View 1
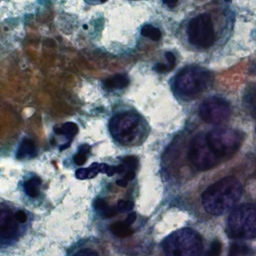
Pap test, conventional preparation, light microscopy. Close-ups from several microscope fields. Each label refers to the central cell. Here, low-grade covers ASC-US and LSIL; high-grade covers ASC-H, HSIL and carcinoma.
Grade: high-grade
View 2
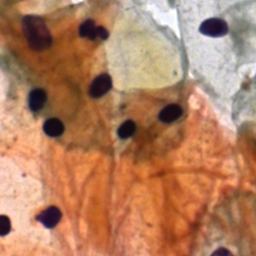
Grade: negative for intraepithelial lesion or malignancy (NILM)
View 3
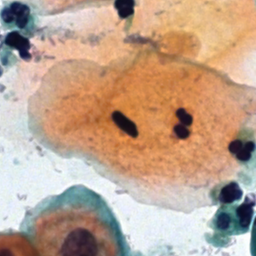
Grade: negative for intraepithelial lesion or malignancy (NILM)
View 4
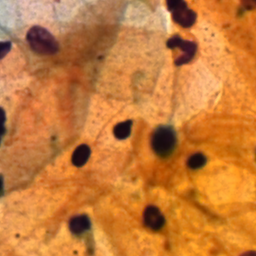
Grade: negative for intraepithelial lesion or malignancy (NILM)